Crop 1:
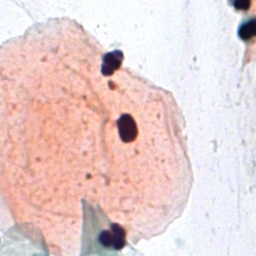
Cervical cytology (conventional smear), Papanicolaou stain.
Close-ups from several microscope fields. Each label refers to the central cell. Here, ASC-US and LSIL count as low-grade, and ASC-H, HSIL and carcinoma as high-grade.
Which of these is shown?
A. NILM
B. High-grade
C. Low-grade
A. NILM
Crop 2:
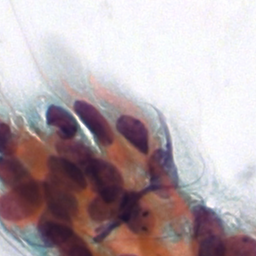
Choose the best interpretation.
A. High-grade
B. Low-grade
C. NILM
A. High-grade
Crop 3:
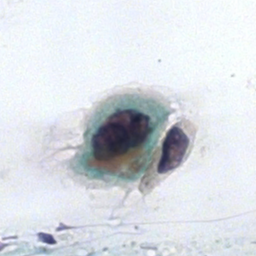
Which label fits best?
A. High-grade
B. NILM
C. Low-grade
A. High-grade